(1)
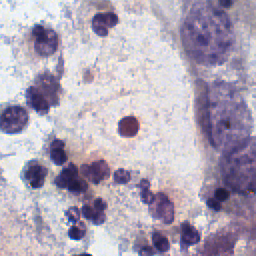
Cervical cytology (conventional smear), Papanicolaou stain.
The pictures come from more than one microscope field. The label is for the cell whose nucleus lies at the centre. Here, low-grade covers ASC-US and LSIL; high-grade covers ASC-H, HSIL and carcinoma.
Grade: negative (NILM)
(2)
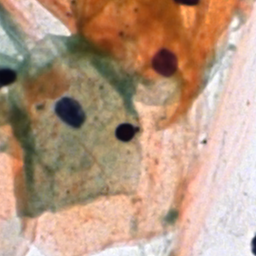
Grade: negative (NILM)
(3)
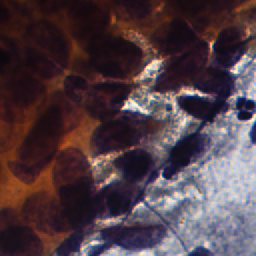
Grade: high-grade
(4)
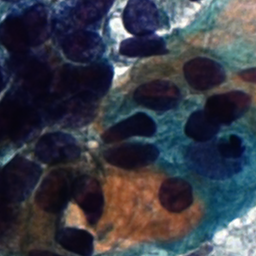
Grade: high-grade
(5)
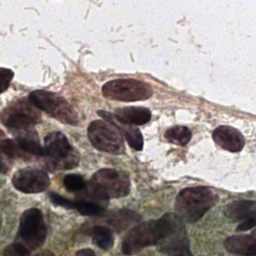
Grade: high-grade